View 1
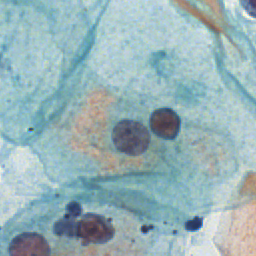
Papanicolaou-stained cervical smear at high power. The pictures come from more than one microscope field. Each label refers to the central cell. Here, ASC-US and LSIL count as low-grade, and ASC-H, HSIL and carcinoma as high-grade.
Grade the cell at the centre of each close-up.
Classified as NILM.
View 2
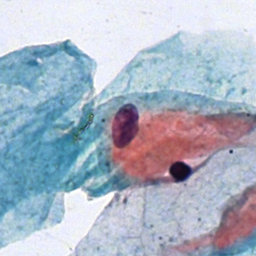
NILM.
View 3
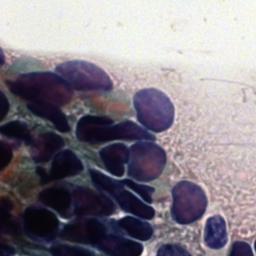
Classified as high-grade (ASC-H or worse).
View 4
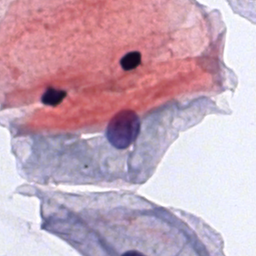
Seen here: NILM.
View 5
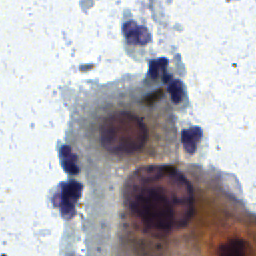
Interpretation: atypical or low-grade squamous change (ASC-US or LSIL).
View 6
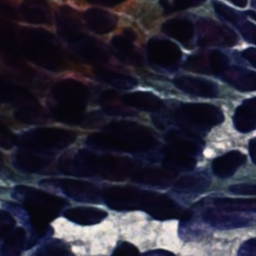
High-grade (ASC-H or worse).